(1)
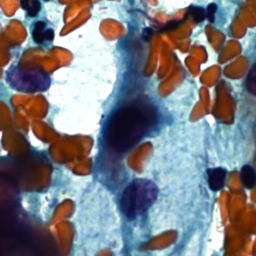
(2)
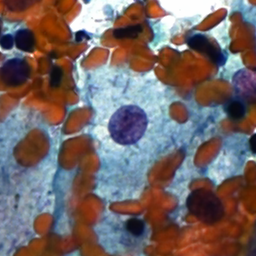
Cervical cytology (conventional smear), Papanicolaou stain.
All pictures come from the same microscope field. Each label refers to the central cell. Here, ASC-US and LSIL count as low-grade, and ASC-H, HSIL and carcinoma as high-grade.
Image 1: negative for intraepithelial lesion or malignancy (NILM)
Image 2: negative for intraepithelial lesion or malignancy (NILM)